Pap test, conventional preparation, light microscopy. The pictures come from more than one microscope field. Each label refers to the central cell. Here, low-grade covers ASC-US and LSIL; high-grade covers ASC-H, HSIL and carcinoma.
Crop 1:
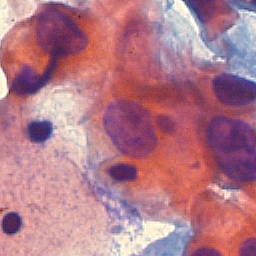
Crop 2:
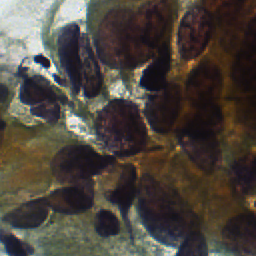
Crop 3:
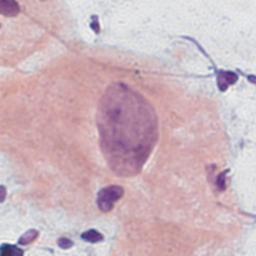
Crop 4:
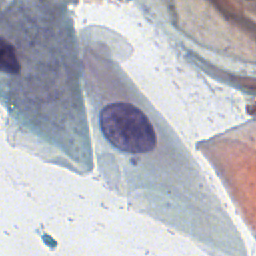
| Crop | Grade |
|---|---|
| 1 | low-grade range, ASC-US to LSIL |
| 2 | high-grade (ASC-H or worse) |
| 3 | low-grade range, ASC-US to LSIL |
| 4 | low-grade range, ASC-US to LSIL |